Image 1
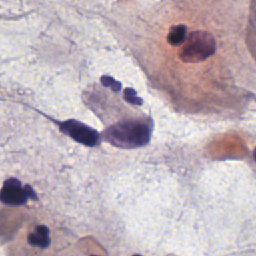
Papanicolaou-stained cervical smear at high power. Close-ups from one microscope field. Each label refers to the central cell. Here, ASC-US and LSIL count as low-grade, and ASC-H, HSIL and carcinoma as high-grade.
Grade: negative (NILM)
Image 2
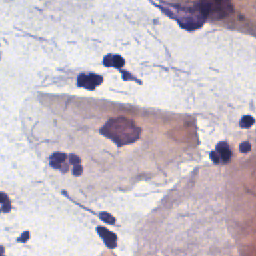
Grade: negative (NILM)
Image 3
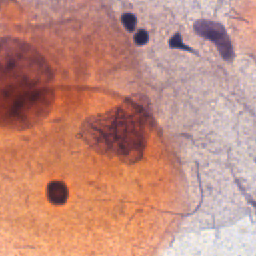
Grade: low-grade range, ASC-US to LSIL
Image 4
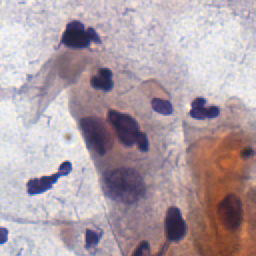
Grade: negative (NILM)
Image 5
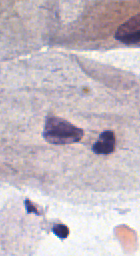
Grade: negative (NILM)
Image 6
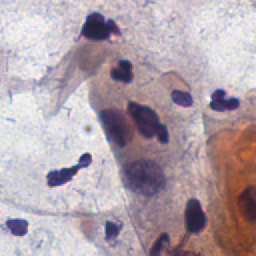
Grade: negative (NILM)
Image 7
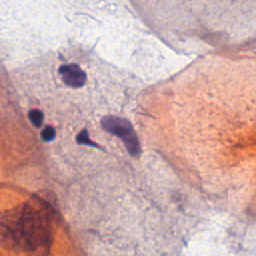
Grade: negative (NILM)
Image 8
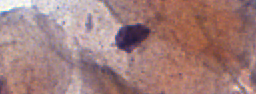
Grade: negative (NILM)